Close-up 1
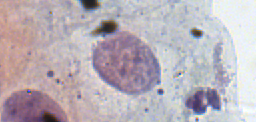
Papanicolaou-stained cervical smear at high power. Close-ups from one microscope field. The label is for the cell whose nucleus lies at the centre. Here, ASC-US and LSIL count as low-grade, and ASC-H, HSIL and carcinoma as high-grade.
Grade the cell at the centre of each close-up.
Seen here: low-grade range, ASC-US to LSIL.
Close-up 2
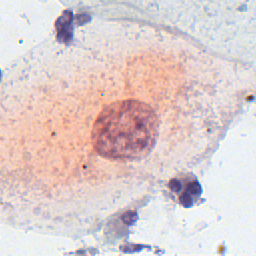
Classified as low-grade range, ASC-US to LSIL.
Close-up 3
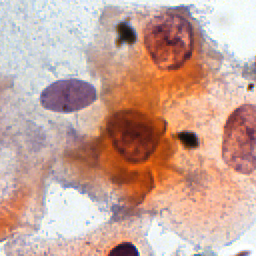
Low-grade range, ASC-US to LSIL.
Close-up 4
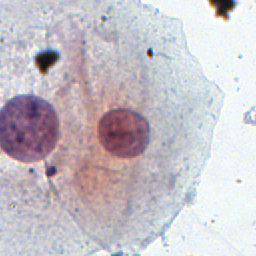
Seen here: low-grade range, ASC-US to LSIL.